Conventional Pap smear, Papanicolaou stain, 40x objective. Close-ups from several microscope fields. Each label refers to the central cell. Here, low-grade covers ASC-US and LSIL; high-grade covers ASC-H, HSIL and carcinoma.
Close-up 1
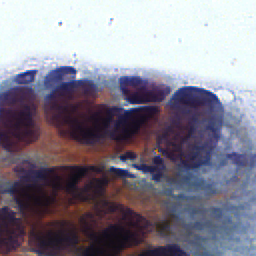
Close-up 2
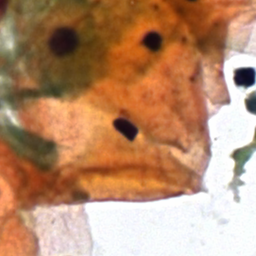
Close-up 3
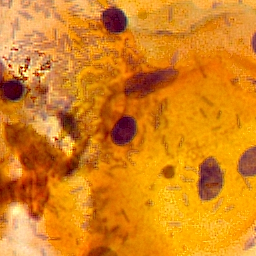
Close-up 1: high-grade (ASC-H or worse)
Close-up 2: negative for intraepithelial lesion or malignancy (NILM)
Close-up 3: negative for intraepithelial lesion or malignancy (NILM)